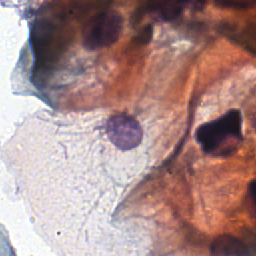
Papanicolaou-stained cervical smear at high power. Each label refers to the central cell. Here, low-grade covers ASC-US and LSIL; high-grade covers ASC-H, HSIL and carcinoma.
Read as negative (NILM).